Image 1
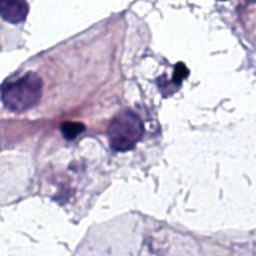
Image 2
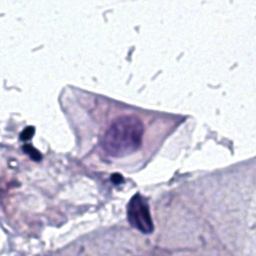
Pap test, conventional preparation, light microscopy.
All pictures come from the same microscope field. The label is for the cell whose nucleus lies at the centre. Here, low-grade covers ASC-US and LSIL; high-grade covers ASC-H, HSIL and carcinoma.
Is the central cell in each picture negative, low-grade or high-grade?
Image 1: negative for intraepithelial lesion or malignancy (NILM)
Image 2: negative for intraepithelial lesion or malignancy (NILM)